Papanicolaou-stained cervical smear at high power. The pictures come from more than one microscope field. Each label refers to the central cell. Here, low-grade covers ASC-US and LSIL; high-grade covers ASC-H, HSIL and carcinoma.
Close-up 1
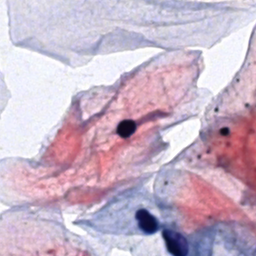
NILM.
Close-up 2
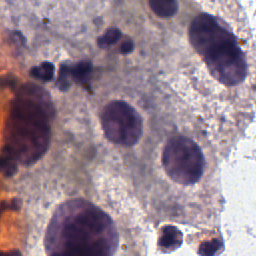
Seen here: low-grade.
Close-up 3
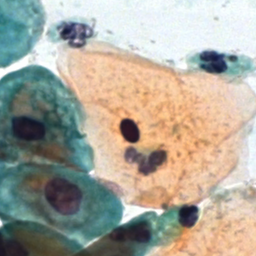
Read as NILM.
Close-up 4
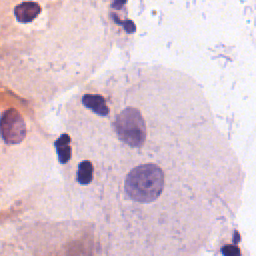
Classified as NILM.
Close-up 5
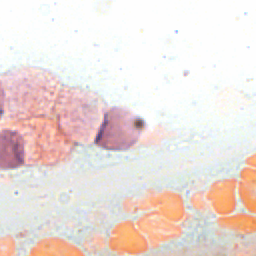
NILM.
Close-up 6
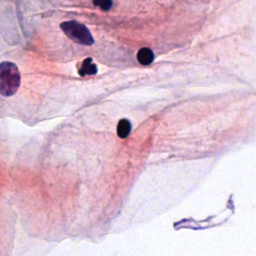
Interpretation: NILM.